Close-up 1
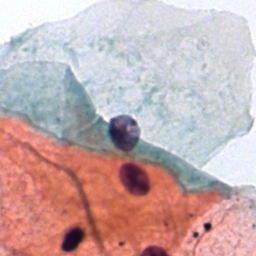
Papanicolaou-stained cervical smear at high power.
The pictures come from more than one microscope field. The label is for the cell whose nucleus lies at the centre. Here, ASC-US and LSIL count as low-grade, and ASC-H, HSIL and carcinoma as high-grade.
Interpretation: negative (NILM).
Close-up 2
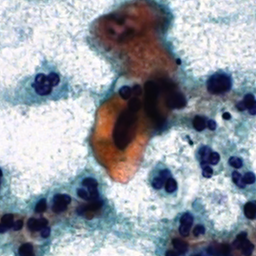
Read as high-grade.
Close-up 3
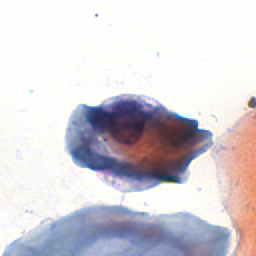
Interpretation: low-grade range, ASC-US to LSIL.
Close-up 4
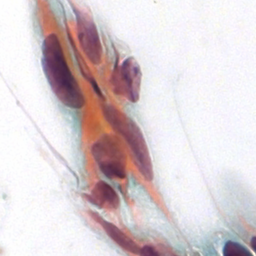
Classified as high-grade.
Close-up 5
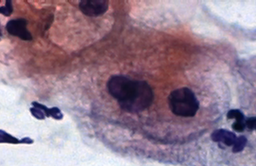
Classified as negative (NILM).